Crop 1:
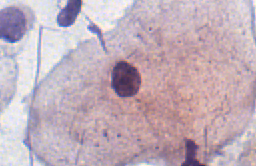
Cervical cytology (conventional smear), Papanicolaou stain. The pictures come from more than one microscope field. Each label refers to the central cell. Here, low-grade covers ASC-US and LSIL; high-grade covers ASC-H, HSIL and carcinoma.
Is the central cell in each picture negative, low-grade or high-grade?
Read as negative (NILM).
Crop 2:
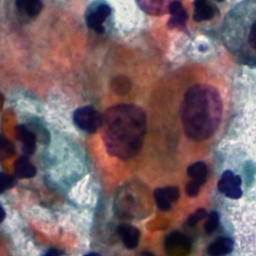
High-grade range, ASC-H to squamous cell carcinoma.
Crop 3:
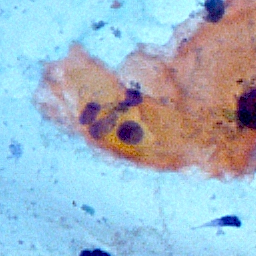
Classified as negative (NILM).
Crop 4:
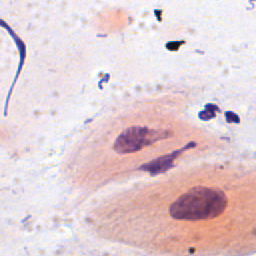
Seen here: negative (NILM).
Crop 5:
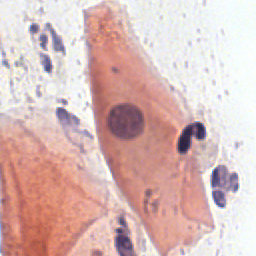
Interpretation: negative (NILM).
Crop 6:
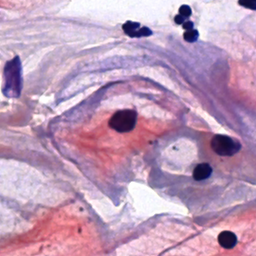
Interpretation: negative (NILM).
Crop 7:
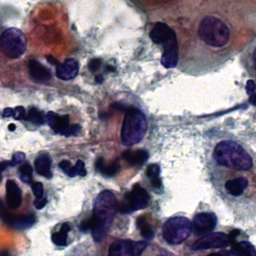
Read as high-grade range, ASC-H to squamous cell carcinoma.
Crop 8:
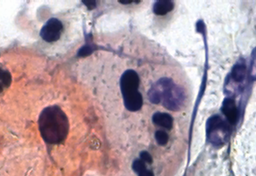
Seen here: low-grade (ASC-US or LSIL).